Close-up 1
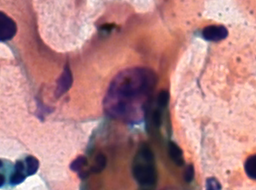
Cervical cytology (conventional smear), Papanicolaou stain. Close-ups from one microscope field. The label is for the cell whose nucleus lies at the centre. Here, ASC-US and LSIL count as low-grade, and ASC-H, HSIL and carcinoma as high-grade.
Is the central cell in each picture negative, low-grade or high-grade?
Seen here: low-grade (ASC-US or LSIL).
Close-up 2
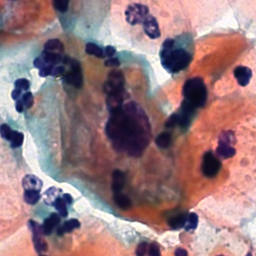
Low-grade (ASC-US or LSIL).